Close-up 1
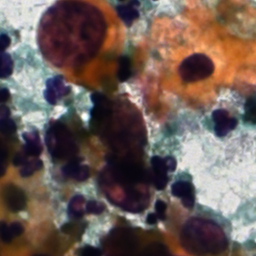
Papanicolaou-stained cervical smear at high power.
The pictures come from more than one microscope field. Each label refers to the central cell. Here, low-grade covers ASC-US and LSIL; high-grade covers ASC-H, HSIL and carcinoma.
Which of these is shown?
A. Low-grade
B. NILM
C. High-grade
C. High-grade
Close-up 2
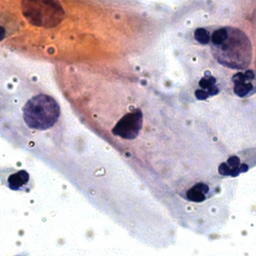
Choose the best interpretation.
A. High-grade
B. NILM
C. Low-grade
B. NILM